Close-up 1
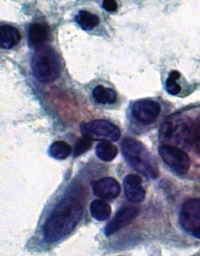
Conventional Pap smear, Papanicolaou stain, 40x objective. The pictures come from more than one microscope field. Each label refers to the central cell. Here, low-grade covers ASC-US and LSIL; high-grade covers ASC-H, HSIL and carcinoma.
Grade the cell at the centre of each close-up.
High-grade squamous abnormality (ASC-H, HSIL or carcinoma).
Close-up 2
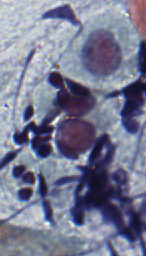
Read as negative for intraepithelial lesion or malignancy (NILM).
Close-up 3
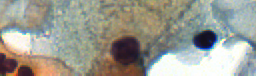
Read as negative for intraepithelial lesion or malignancy (NILM).
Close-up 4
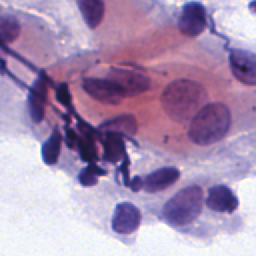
Classified as negative for intraepithelial lesion or malignancy (NILM).
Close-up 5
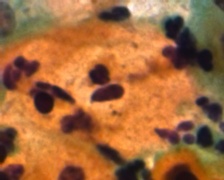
Interpretation: negative for intraepithelial lesion or malignancy (NILM).
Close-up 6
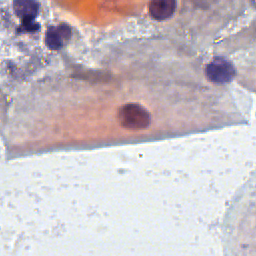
Classified as negative for intraepithelial lesion or malignancy (NILM).